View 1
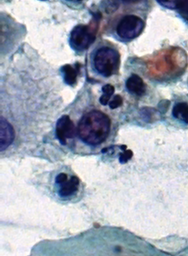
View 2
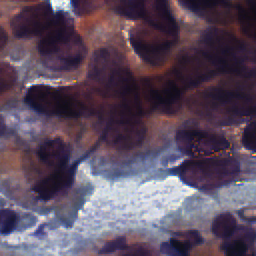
Conventional Pap smear, Papanicolaou stain, 40x objective.
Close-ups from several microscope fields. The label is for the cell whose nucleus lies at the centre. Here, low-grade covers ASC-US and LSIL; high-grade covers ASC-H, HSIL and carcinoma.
View 1: high-grade (ASC-H or worse)
View 2: high-grade (ASC-H or worse)